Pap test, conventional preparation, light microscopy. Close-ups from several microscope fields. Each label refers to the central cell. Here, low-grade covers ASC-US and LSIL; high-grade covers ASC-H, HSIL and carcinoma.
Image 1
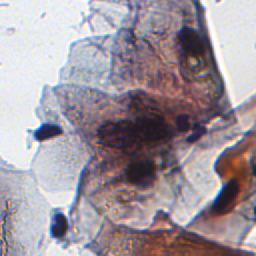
Grade: negative (NILM)
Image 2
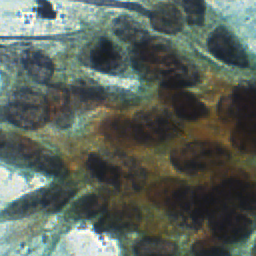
Grade: high-grade (ASC-H or worse)
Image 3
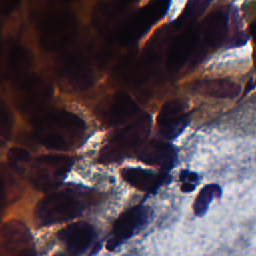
Grade: high-grade (ASC-H or worse)
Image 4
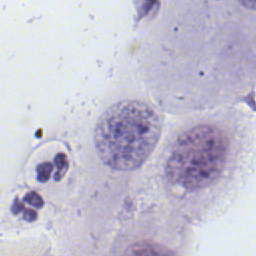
Grade: low-grade (ASC-US or LSIL)
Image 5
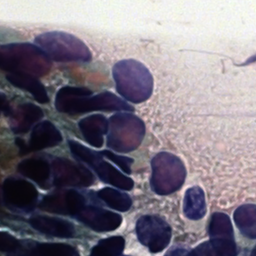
Grade: high-grade (ASC-H or worse)